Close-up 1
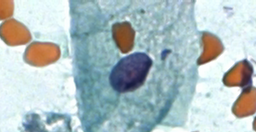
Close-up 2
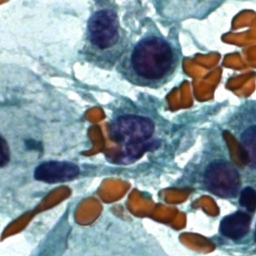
Papanicolaou-stained cervical smear at high power.
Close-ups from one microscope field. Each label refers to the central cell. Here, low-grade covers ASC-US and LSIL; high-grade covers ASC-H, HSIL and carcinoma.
Close-up 1: NILM
Close-up 2: NILM